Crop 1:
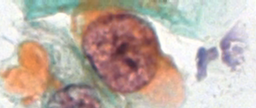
Pap test, conventional preparation, light microscopy.
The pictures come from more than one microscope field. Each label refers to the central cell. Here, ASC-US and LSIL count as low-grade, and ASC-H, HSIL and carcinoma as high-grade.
Seen here: high-grade (ASC-H or worse).
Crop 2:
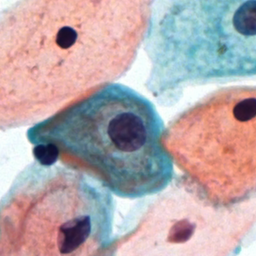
NILM.
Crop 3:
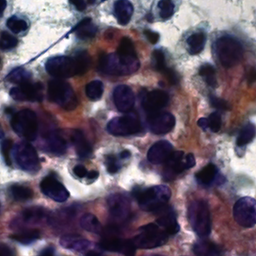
Classified as high-grade (ASC-H or worse).